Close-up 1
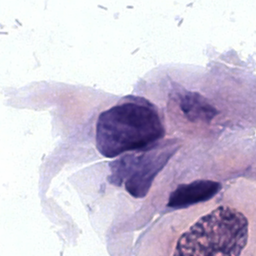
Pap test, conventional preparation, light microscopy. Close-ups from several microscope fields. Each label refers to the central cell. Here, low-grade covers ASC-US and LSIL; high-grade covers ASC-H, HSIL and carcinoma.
Grade: low-grade range, ASC-US to LSIL
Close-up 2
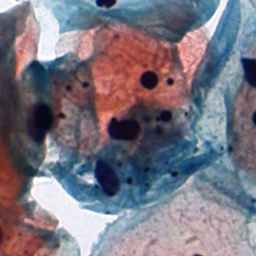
Grade: negative (NILM)
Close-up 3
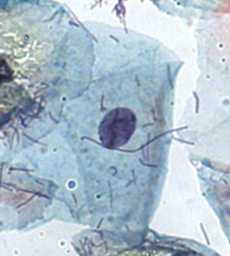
Grade: negative (NILM)
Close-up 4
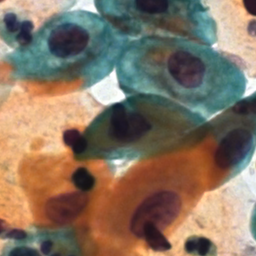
Grade: negative (NILM)
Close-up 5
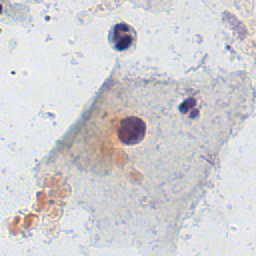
Grade: negative (NILM)
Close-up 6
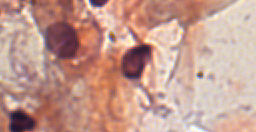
Grade: negative (NILM)